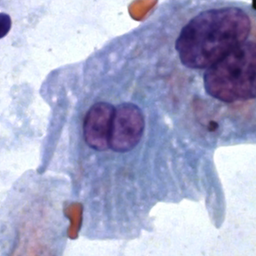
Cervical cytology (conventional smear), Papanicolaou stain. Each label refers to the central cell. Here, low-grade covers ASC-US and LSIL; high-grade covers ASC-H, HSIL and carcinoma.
Grade: atypical or low-grade squamous change (ASC-US or LSIL)